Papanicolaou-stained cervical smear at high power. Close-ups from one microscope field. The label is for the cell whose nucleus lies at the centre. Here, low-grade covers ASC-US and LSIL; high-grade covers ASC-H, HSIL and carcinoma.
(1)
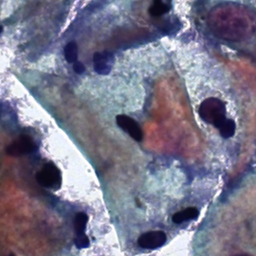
Grade: negative (NILM)
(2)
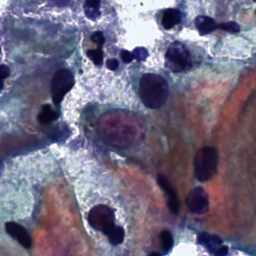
Grade: negative (NILM)
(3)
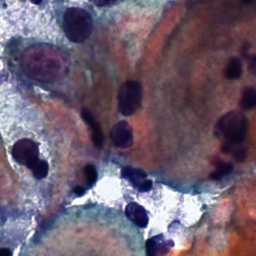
Grade: negative (NILM)
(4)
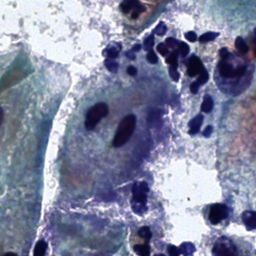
Grade: negative (NILM)
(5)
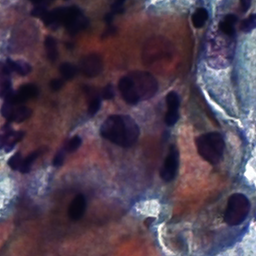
Grade: negative (NILM)
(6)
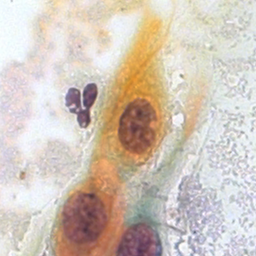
Grade: negative (NILM)
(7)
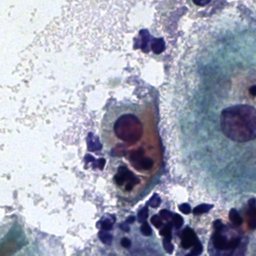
Grade: negative (NILM)
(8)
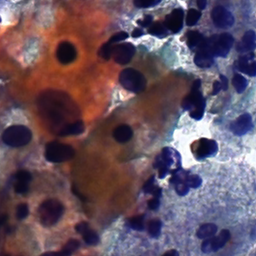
Grade: negative (NILM)